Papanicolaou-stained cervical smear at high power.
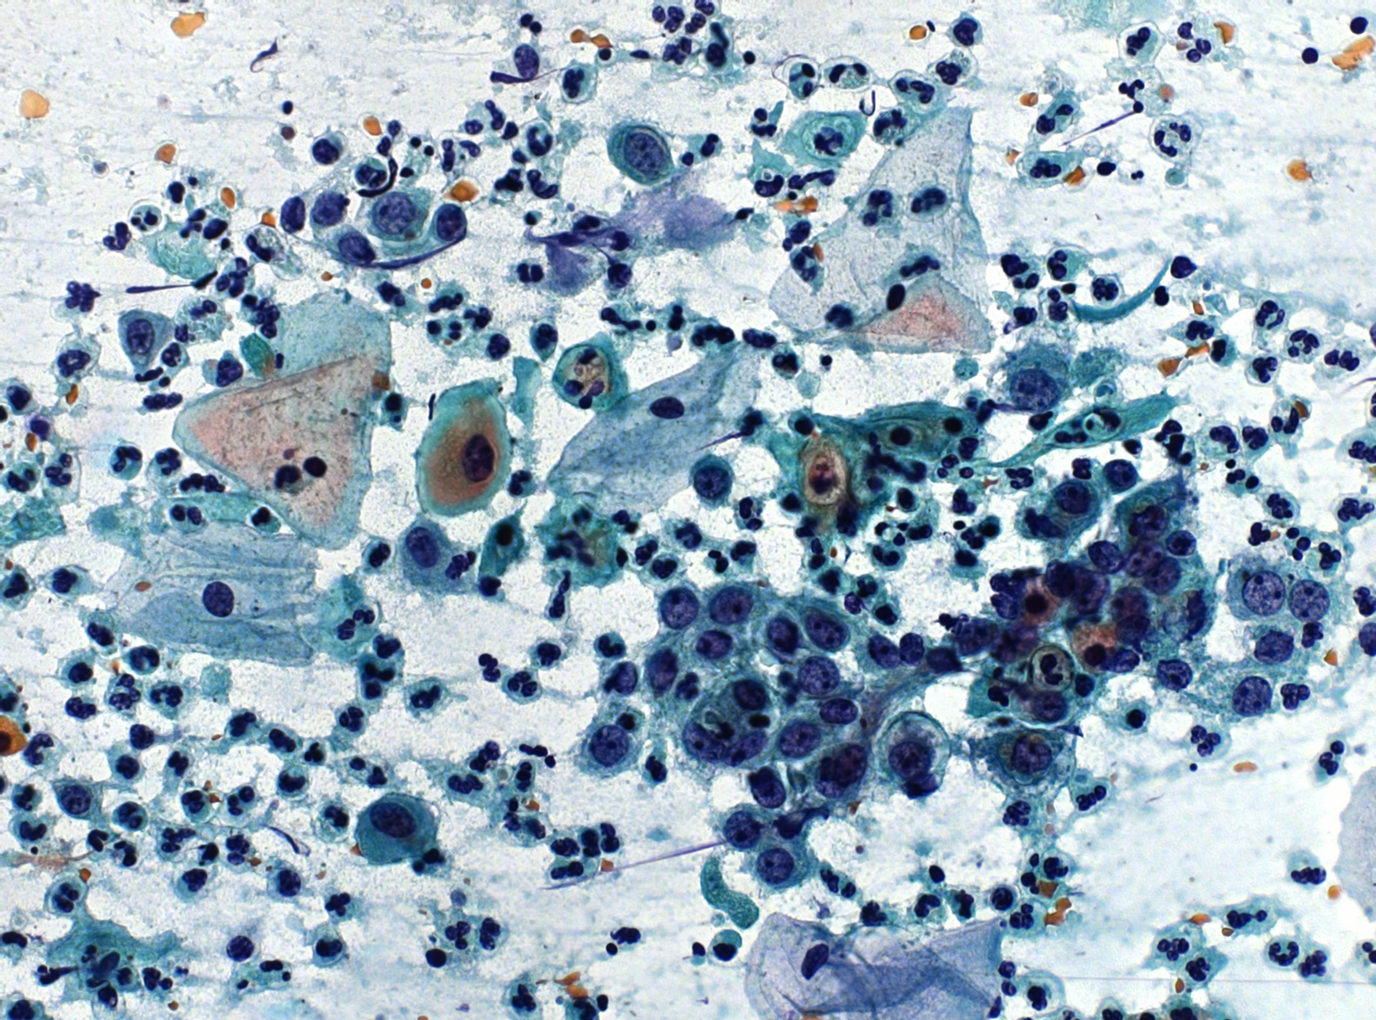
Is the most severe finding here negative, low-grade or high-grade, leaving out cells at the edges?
High-grade (ASC-H or worse).
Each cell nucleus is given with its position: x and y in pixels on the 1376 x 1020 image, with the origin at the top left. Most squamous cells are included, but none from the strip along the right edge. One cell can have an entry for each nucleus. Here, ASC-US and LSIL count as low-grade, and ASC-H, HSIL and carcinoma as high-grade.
High-grade (ASC-H or worse): x=639, y=152; x=292, y=207; x=337, y=207; x=397, y=213; x=448, y=228; x=351, y=243; x=141, y=336; x=1031, y=387; x=710, y=473; x=1078, y=490; x=420, y=539; x=1104, y=553; x=1143, y=555; x=1162, y=570; x=1088, y=579; x=1134, y=597; x=677, y=599; x=1257, y=600; x=741, y=611; x=829, y=627; x=974, y=630; x=1016, y=643; x=887, y=650; x=670, y=662; x=1178, y=672; x=622, y=678; x=1253, y=691; x=1053, y=707; x=798, y=735; x=700, y=738; x=609, y=743; x=1042, y=747; x=909, y=755; x=397, y=815; x=742, y=828; x=776, y=862
Low-grade: x=479, y=452; x=218, y=595
NILM: x=894, y=294; x=670, y=406; x=318, y=467; x=813, y=955